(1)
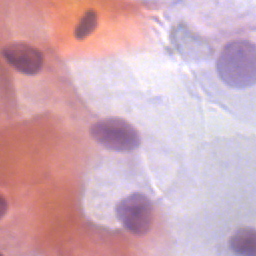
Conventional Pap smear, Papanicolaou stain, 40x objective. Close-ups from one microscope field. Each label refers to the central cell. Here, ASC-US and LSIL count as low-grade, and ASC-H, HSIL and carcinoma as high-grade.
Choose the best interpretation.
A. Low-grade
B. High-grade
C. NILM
C. NILM
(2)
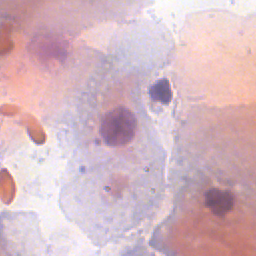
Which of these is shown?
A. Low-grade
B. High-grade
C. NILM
C. NILM
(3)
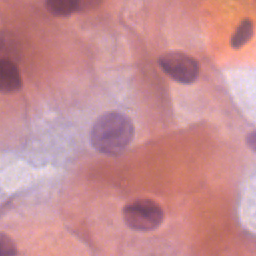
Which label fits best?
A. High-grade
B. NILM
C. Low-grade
B. NILM